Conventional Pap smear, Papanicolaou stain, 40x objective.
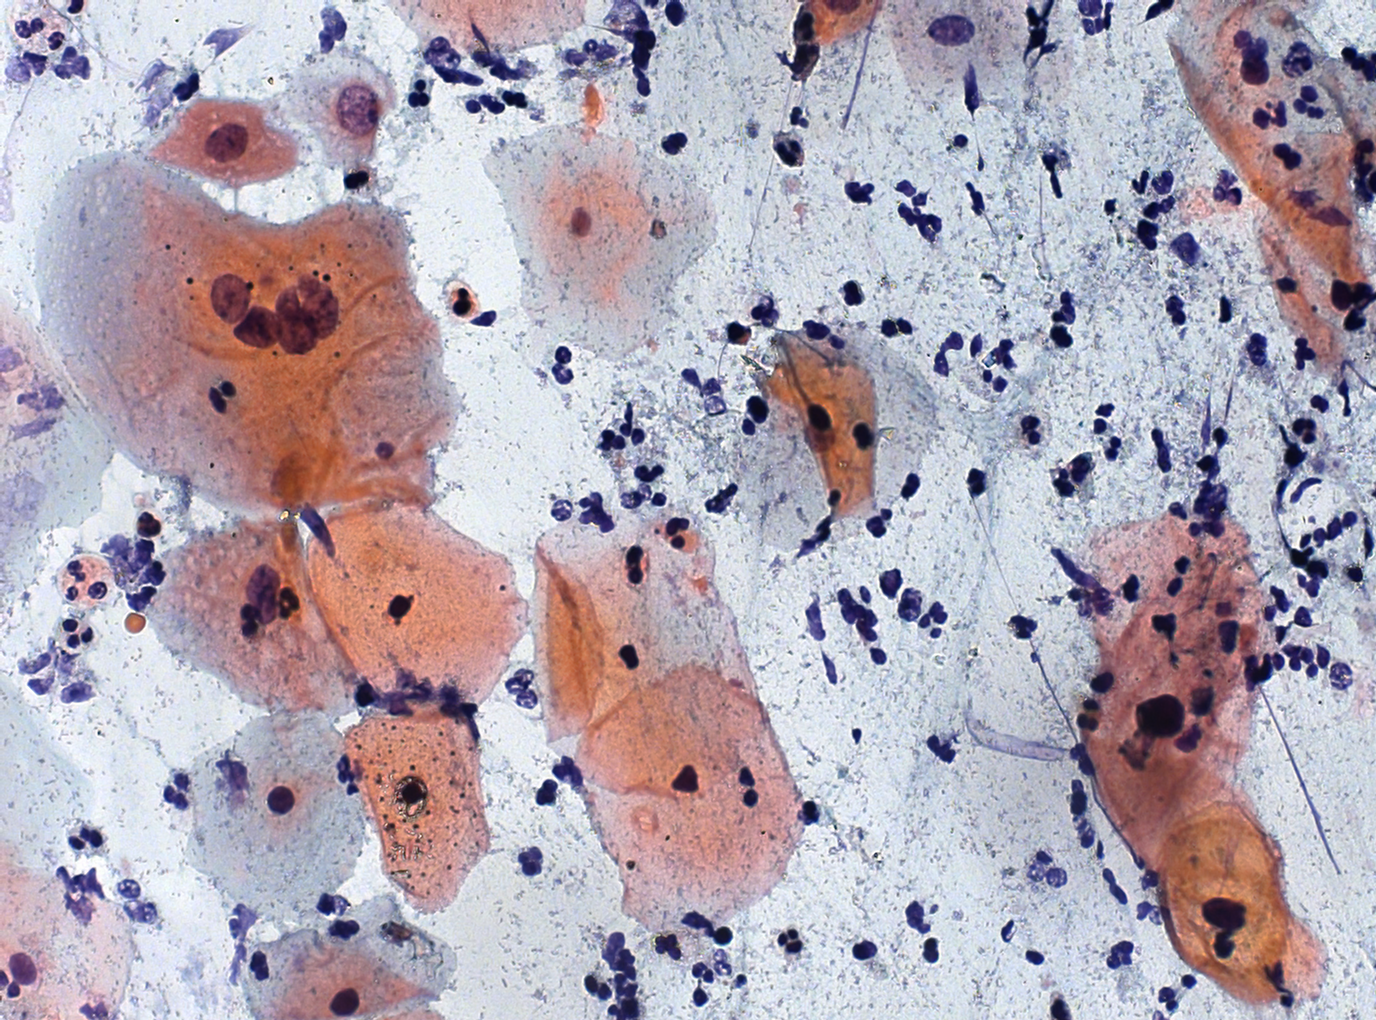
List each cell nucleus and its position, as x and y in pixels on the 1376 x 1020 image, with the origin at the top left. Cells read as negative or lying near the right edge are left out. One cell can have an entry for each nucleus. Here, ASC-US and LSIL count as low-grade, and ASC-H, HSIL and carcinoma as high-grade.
- x=362, y=111: low-grade
- x=227, y=142: low-grade
- x=233, y=297: low-grade
- x=323, y=306: low-grade
- x=297, y=323: low-grade
- x=262, y=328: low-grade
- x=263, y=592: low-grade
- x=1159, y=711: low-grade
- x=1228, y=916: low-grade
Most severe finding listed: low-grade (ASC-US or LSIL).